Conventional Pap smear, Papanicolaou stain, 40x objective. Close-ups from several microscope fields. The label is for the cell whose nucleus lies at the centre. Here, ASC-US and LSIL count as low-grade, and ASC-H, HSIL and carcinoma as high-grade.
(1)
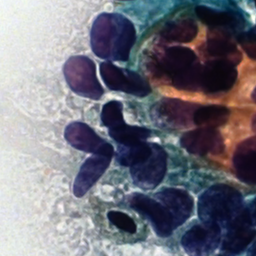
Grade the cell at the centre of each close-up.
High-grade.
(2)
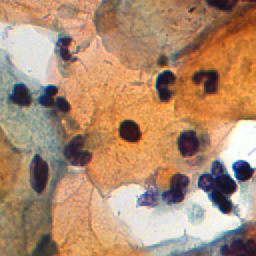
NILM.